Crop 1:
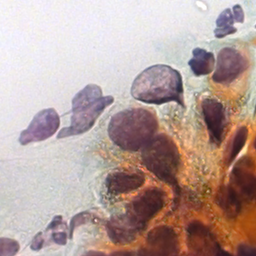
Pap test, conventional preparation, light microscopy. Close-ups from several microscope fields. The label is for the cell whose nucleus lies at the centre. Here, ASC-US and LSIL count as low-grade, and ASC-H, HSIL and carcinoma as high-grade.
High-grade squamous abnormality (ASC-H, HSIL or carcinoma).
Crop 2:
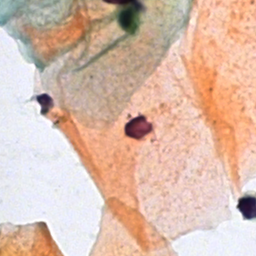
Classified as NILM.
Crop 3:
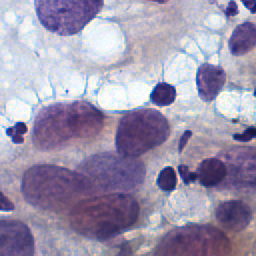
Seen here: high-grade squamous abnormality (ASC-H, HSIL or carcinoma).
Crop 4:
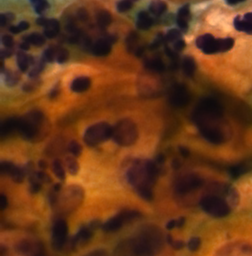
Classified as NILM.
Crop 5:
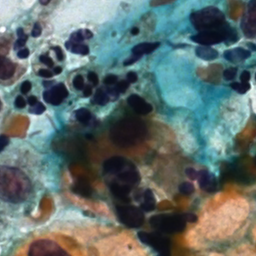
Read as NILM.
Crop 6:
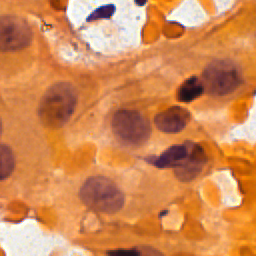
Classified as NILM.
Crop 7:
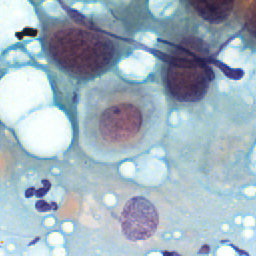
Classified as NILM.
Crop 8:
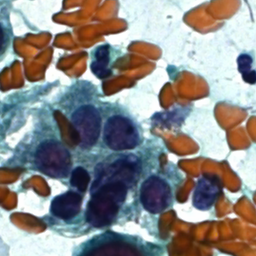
NILM.